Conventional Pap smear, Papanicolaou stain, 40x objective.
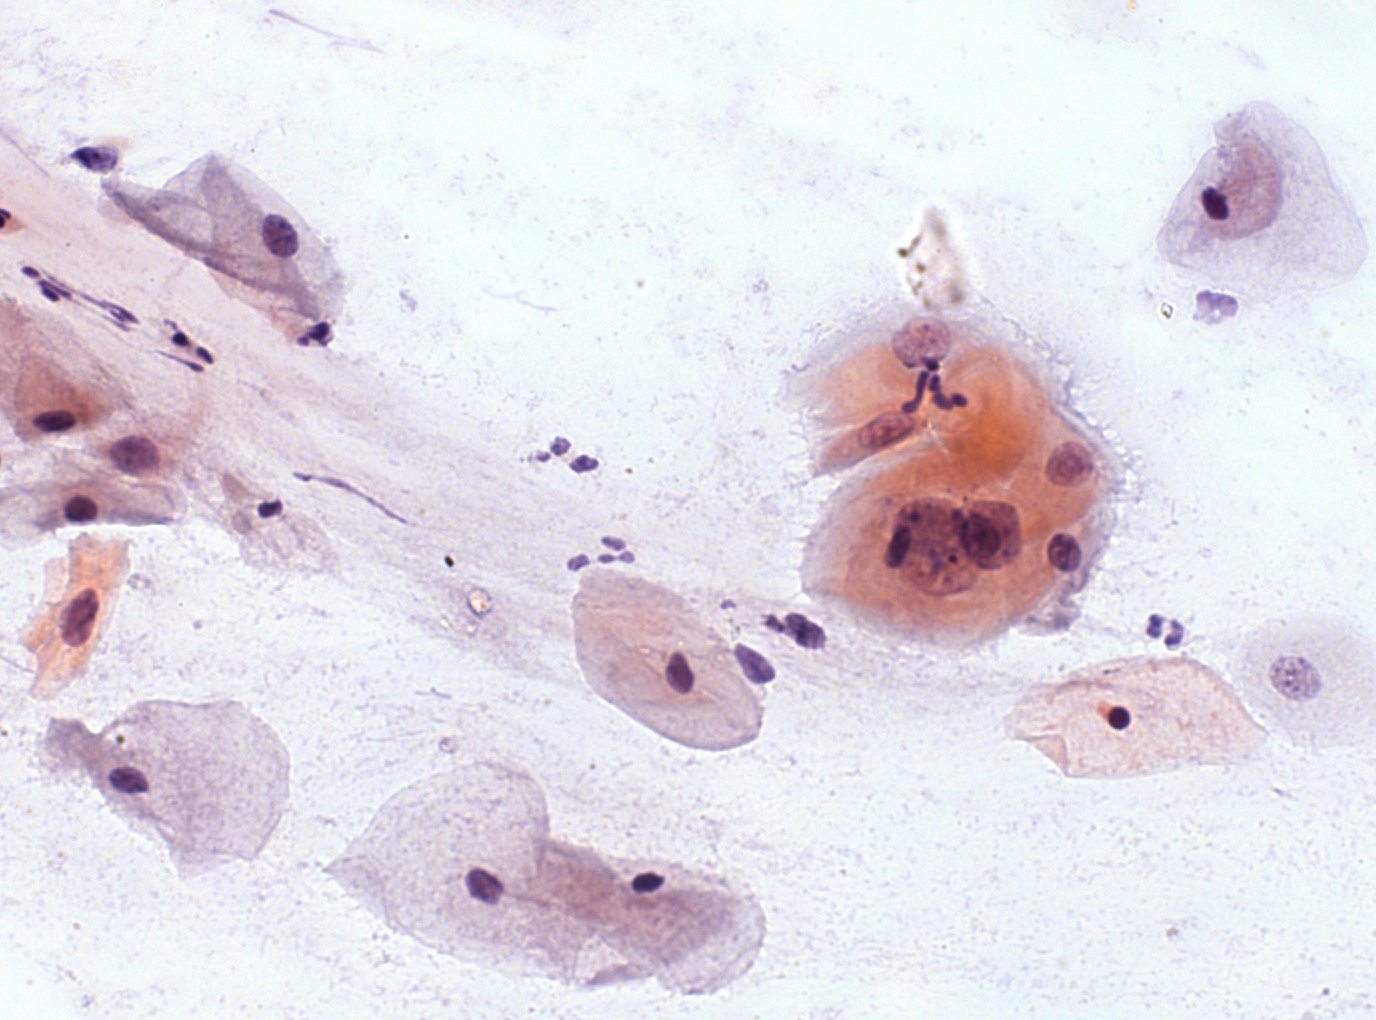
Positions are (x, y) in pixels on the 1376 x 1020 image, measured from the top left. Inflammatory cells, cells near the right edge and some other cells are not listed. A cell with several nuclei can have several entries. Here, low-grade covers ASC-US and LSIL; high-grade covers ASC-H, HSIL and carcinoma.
- (1218, 202): NILM
- (285, 229): NILM
- (919, 341): low-grade
- (69, 416): NILM
- (881, 429): NILM
- (133, 460): NILM
- (1069, 461): low-grade
- (82, 504): NILM
- (1004, 534): low-grade
- (934, 547): low-grade
- (1069, 553): NILM
- (83, 610): low-grade
- (684, 679): NILM
- (1118, 720): NILM
- (128, 776): NILM
- (655, 877): NILM
- (489, 885): NILM
Highest grade among these cells: low-grade range, ASC-US to LSIL.